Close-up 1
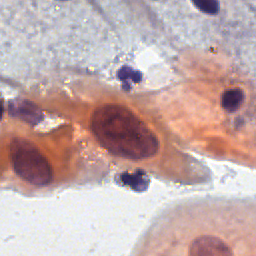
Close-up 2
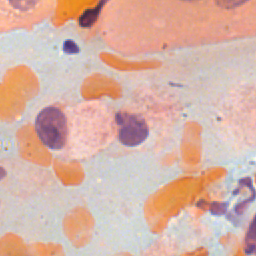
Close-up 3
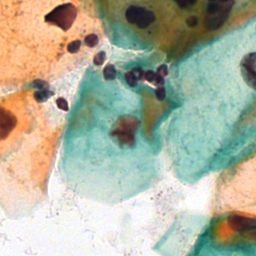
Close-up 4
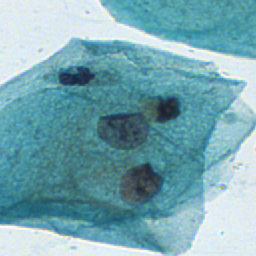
Cervical cytology (conventional smear), Papanicolaou stain.
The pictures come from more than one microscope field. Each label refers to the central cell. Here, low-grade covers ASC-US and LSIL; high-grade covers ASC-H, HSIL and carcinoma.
Close-up 1: low-grade
Close-up 2: negative for intraepithelial lesion or malignancy (NILM)
Close-up 3: negative for intraepithelial lesion or malignancy (NILM)
Close-up 4: negative for intraepithelial lesion or malignancy (NILM)